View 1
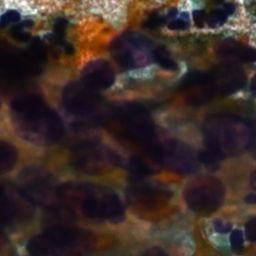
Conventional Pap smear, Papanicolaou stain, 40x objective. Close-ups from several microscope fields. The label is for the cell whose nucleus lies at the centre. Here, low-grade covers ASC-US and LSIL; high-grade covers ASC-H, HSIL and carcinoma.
Grade: high-grade range, ASC-H to squamous cell carcinoma
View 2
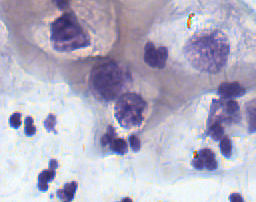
Grade: low-grade (ASC-US or LSIL)
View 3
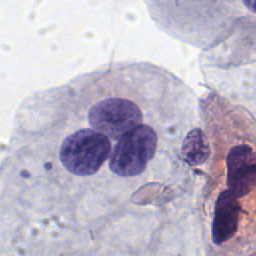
Grade: low-grade (ASC-US or LSIL)
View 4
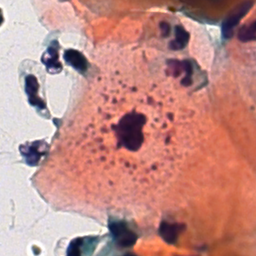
Grade: NILM
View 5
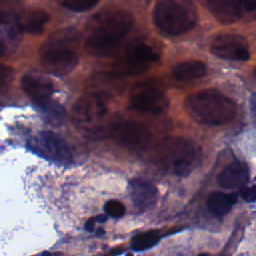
Grade: high-grade range, ASC-H to squamous cell carcinoma
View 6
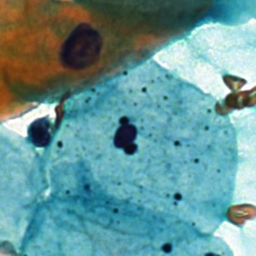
Grade: NILM
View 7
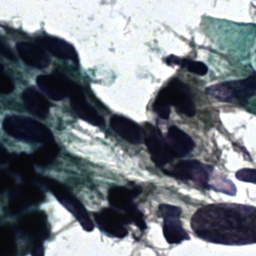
Grade: high-grade range, ASC-H to squamous cell carcinoma
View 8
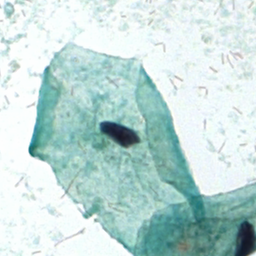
Grade: NILM